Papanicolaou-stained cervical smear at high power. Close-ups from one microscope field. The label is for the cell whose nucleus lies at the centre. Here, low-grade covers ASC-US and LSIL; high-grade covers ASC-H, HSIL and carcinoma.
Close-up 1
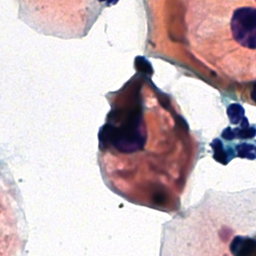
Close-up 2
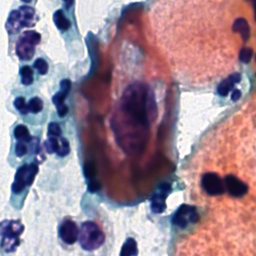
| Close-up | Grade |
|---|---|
| 1 | low-grade |
| 2 | low-grade |